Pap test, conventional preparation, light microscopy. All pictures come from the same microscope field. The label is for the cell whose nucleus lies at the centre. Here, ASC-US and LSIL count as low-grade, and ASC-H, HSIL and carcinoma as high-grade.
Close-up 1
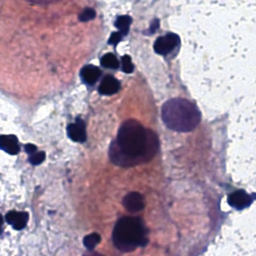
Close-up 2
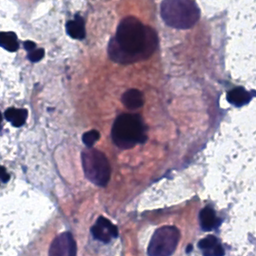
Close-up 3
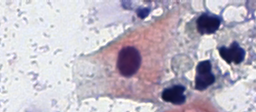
{"close-up_1": "NILM", "close-up_2": "NILM", "close-up_3": "NILM"}